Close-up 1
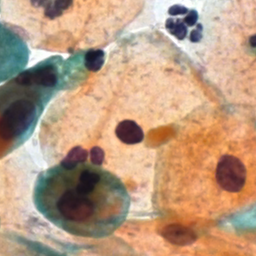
Conventional Pap smear, Papanicolaou stain, 40x objective.
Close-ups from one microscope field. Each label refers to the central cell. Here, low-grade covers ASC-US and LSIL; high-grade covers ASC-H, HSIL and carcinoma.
Seen here: NILM.
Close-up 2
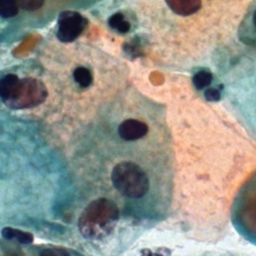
Read as NILM.